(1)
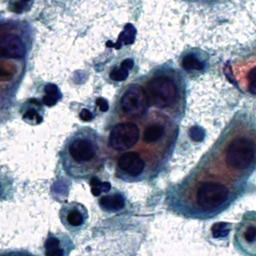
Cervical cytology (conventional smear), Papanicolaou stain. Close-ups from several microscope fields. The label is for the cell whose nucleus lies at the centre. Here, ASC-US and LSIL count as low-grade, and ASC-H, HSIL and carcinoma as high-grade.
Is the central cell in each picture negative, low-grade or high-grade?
Read as high-grade squamous abnormality (ASC-H, HSIL or carcinoma).
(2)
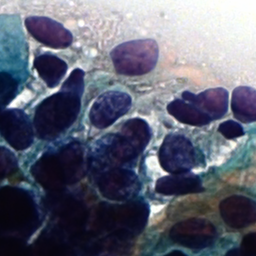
Seen here: high-grade squamous abnormality (ASC-H, HSIL or carcinoma).
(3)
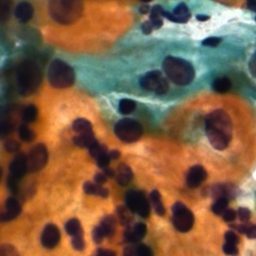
Classified as NILM.
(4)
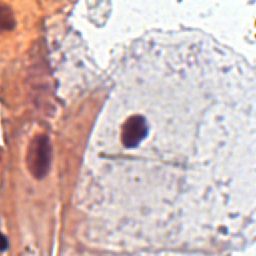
NILM.
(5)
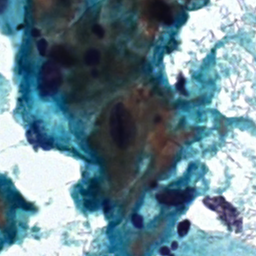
Read as NILM.
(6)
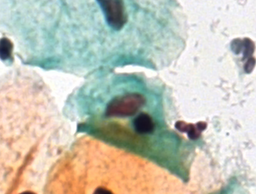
Read as NILM.
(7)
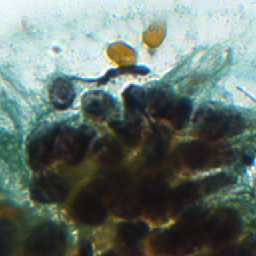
Seen here: high-grade squamous abnormality (ASC-H, HSIL or carcinoma).
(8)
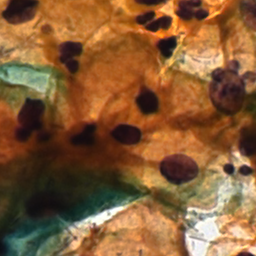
Seen here: NILM.